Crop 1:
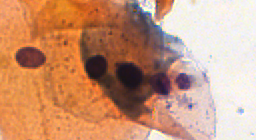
Papanicolaou-stained cervical smear at high power.
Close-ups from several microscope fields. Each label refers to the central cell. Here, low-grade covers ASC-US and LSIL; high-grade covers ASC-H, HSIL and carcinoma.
Classified as negative (NILM).
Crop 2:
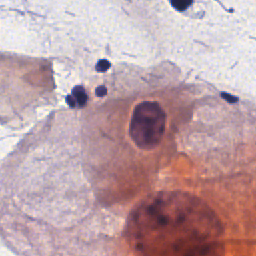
Interpretation: negative (NILM).
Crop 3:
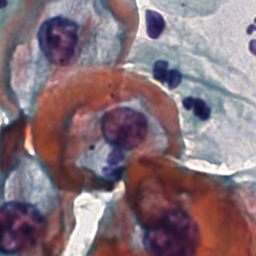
Seen here: atypical or low-grade squamous change (ASC-US or LSIL).
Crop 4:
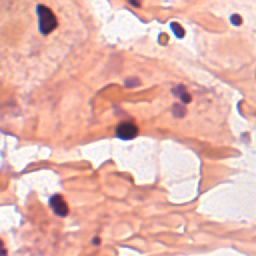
Negative (NILM).